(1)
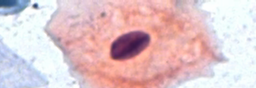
Pap test, conventional preparation, light microscopy.
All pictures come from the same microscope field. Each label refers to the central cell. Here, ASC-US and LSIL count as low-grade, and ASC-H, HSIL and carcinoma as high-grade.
Seen here: negative for intraepithelial lesion or malignancy (NILM).
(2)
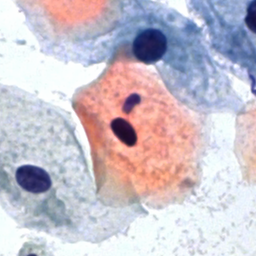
Negative for intraepithelial lesion or malignancy (NILM).
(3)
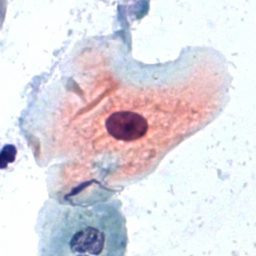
Seen here: negative for intraepithelial lesion or malignancy (NILM).